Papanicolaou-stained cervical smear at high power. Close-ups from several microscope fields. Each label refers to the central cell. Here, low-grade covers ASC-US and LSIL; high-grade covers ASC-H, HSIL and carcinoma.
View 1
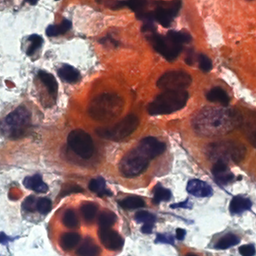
Seen here: high-grade.
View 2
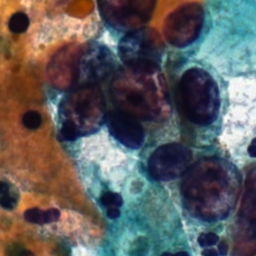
Classified as high-grade.